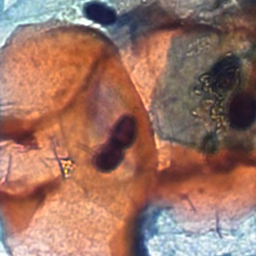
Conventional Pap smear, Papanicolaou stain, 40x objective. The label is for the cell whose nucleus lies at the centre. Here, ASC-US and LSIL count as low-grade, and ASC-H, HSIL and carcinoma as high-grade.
Seen here: low-grade range, ASC-US to LSIL.